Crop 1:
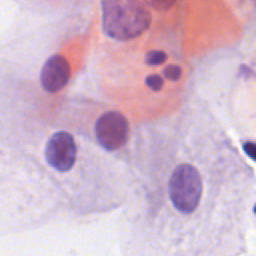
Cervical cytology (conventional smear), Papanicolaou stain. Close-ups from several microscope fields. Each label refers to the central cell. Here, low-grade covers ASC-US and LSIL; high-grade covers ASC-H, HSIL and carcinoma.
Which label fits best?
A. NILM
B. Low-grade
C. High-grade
A. NILM
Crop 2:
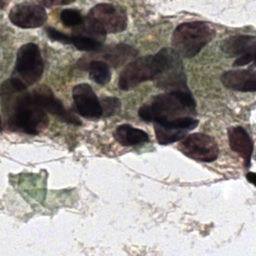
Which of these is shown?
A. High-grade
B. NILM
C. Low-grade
A. High-grade
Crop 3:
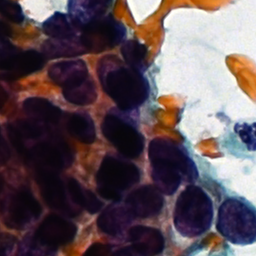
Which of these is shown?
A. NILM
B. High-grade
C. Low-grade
B. High-grade